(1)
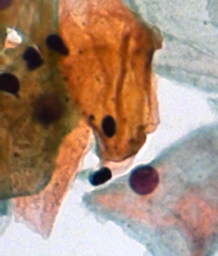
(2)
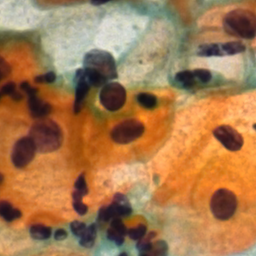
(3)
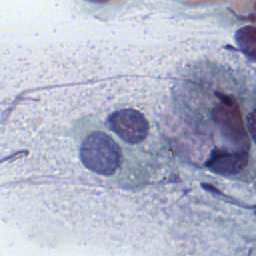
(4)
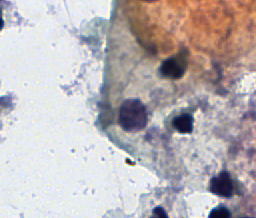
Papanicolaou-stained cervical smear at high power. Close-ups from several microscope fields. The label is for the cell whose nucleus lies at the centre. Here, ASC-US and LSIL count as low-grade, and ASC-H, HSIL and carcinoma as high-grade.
Image 1: NILM
Image 2: NILM
Image 3: NILM
Image 4: NILM